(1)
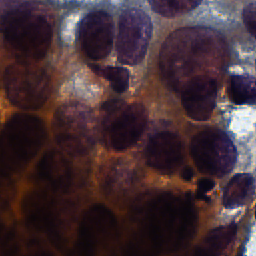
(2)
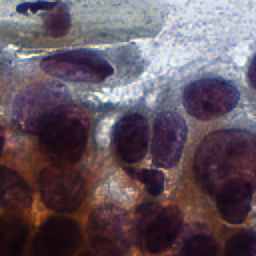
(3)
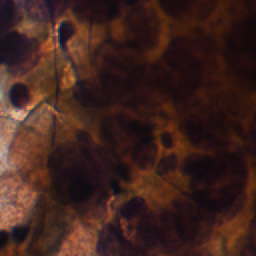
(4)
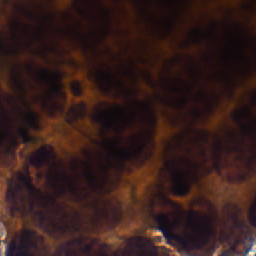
Cervical cytology (conventional smear), Papanicolaou stain.
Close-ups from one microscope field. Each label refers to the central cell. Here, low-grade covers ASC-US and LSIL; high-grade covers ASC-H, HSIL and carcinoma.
Image 1: high-grade squamous abnormality (ASC-H, HSIL or carcinoma)
Image 2: high-grade squamous abnormality (ASC-H, HSIL or carcinoma)
Image 3: high-grade squamous abnormality (ASC-H, HSIL or carcinoma)
Image 4: high-grade squamous abnormality (ASC-H, HSIL or carcinoma)